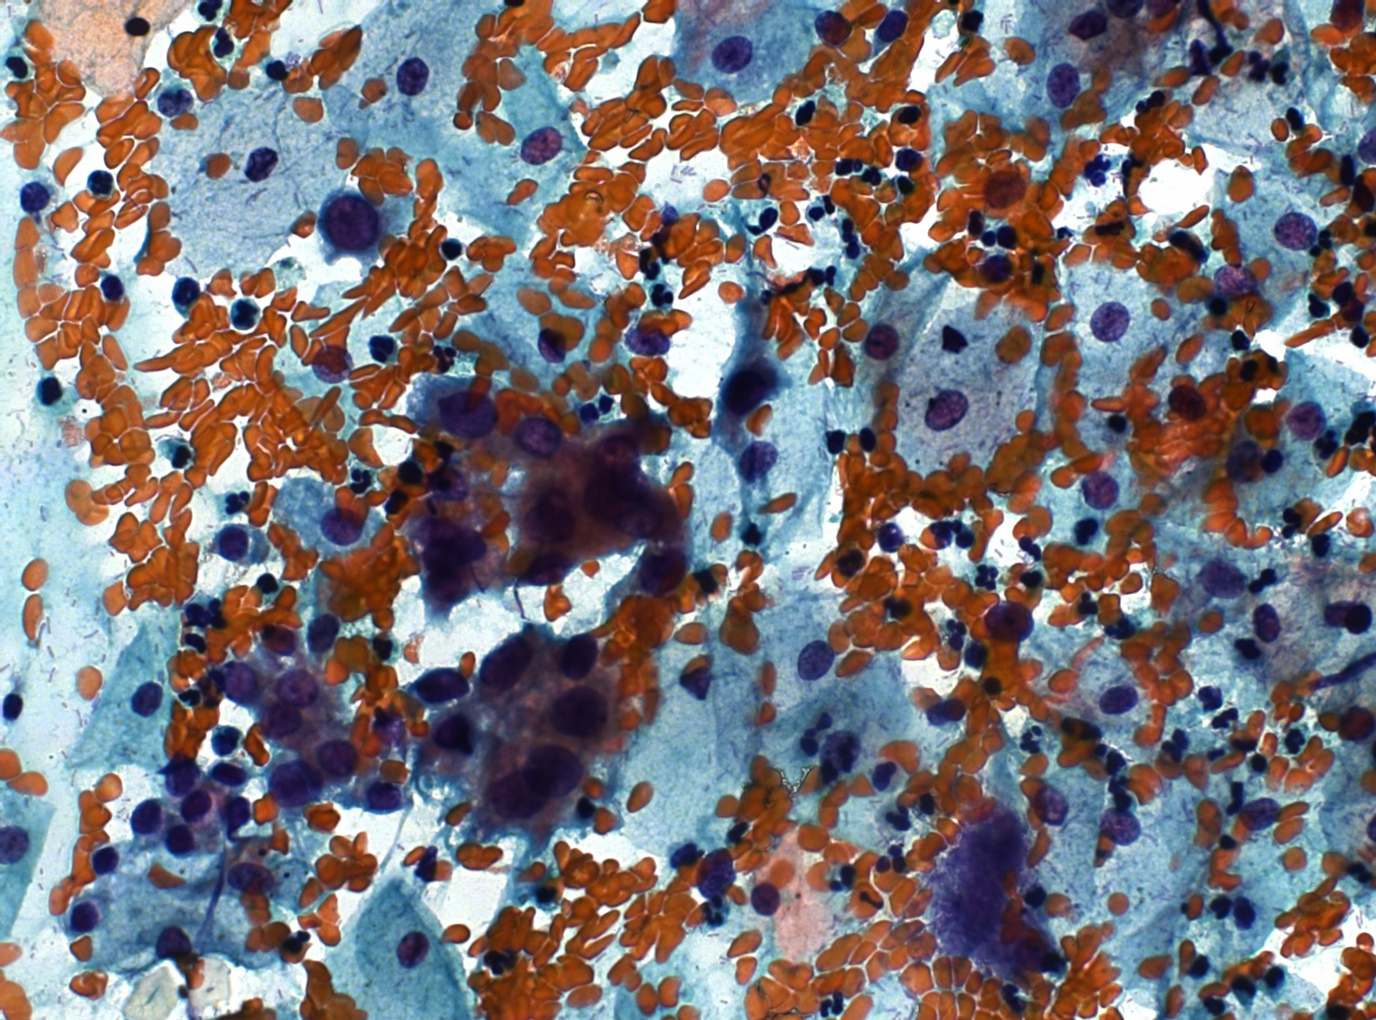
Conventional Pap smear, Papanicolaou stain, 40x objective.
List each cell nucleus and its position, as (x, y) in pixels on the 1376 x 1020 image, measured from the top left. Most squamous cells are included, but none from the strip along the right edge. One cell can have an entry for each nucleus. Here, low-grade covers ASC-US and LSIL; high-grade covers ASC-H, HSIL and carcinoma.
NILM at (1088, 21)
NILM at (137, 24)
NILM at (738, 51)
NILM at (417, 72)
NILM at (1064, 84)
NILM at (542, 146)
NILM at (262, 165)
High-grade at (352, 221)
NILM at (1236, 279)
NILM at (1110, 325)
NILM at (879, 337)
NILM at (552, 341)
NILM at (335, 368)
NILM at (747, 391)
NILM at (948, 404)
High-grade at (465, 410)
High-grade at (539, 434)
NILM at (1121, 438)
High-grade at (615, 455)
NILM at (762, 459)
NILM at (1099, 481)
High-grade at (447, 482)
High-grade at (635, 520)
NILM at (340, 525)
High-grade at (552, 527)
NILM at (238, 542)
High-grade at (447, 550)
High-grade at (665, 569)
High-grade at (552, 574)
NILM at (1212, 577)
High-grade at (449, 583)
NILM at (1271, 620)
High-grade at (325, 633)
High-grade at (579, 650)
NILM at (813, 663)
High-grade at (498, 669)
High-grade at (242, 678)
High-grade at (447, 679)
NILM at (700, 683)
High-grade at (297, 684)
NILM at (1115, 699)
NILM at (148, 702)
High-grade at (280, 712)
High-grade at (573, 712)
High-grade at (452, 727)
NILM at (229, 737)
NILM at (834, 746)
High-grade at (342, 748)
High-grade at (558, 767)
NILM at (232, 772)
NILM at (179, 776)
High-grade at (297, 788)
High-grade at (520, 790)
NILM at (383, 794)
NILM at (1045, 800)
NILM at (199, 803)
NILM at (149, 814)
NILM at (1261, 816)
NILM at (1118, 825)
NILM at (9, 845)
NILM at (105, 857)
NILM at (247, 879)
NILM at (768, 896)
NILM at (1245, 910)
NILM at (85, 915)
NILM at (175, 940)
NILM at (422, 944)
Listed nuclei by grade: 43 NILM and 24 high-grade.
Highest grade among these cells: high-grade squamous abnormality (ASC-H, HSIL or carcinoma).